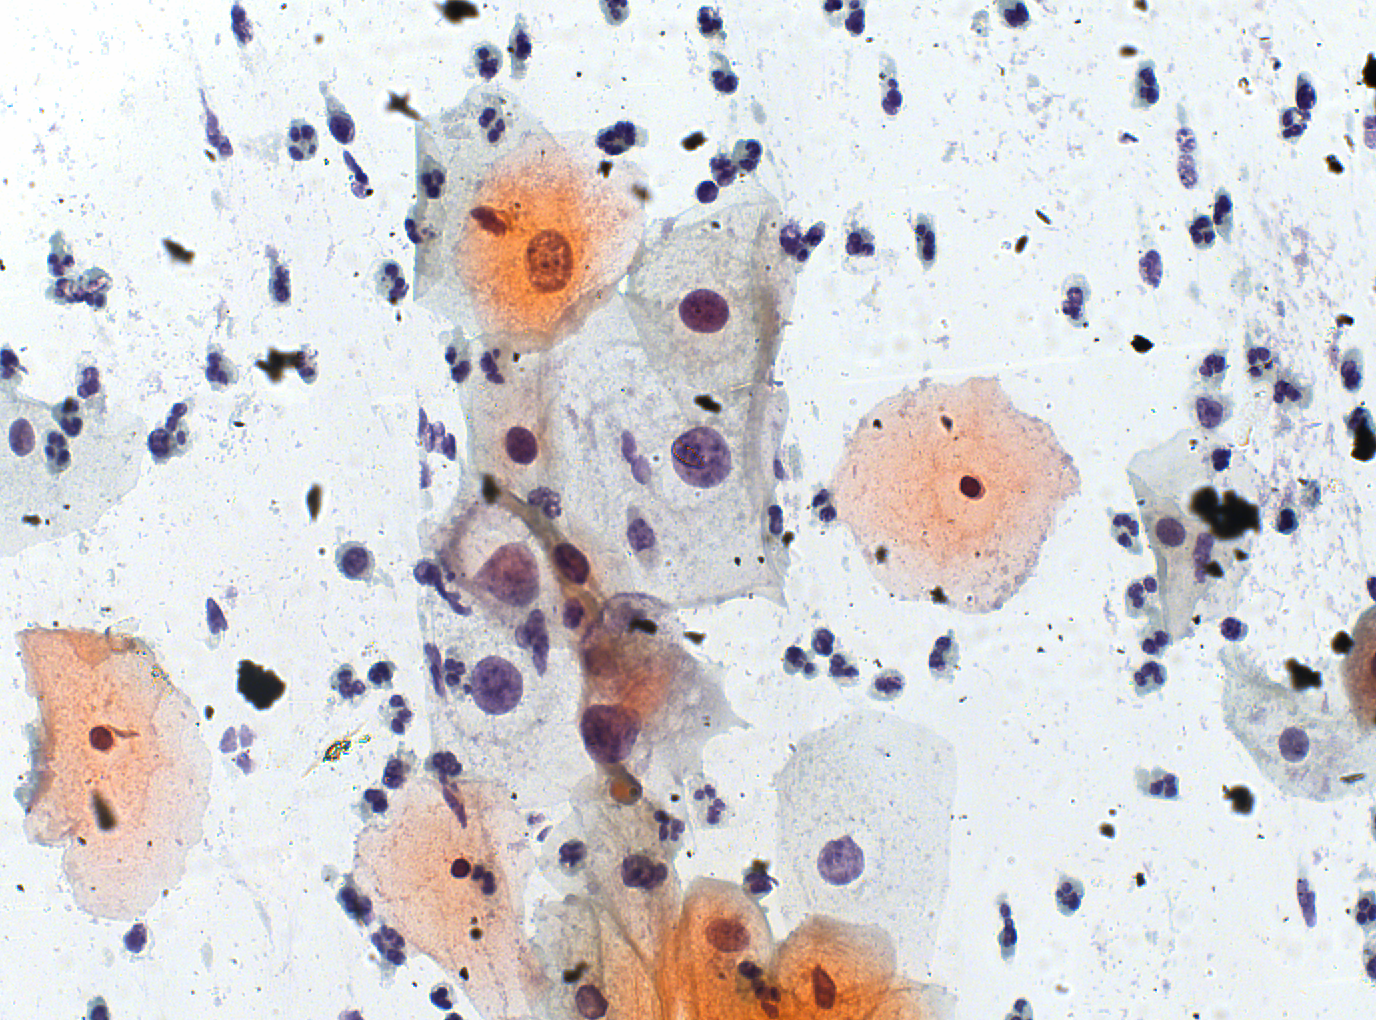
Conventional Pap smear, Papanicolaou stain, 40x objective.
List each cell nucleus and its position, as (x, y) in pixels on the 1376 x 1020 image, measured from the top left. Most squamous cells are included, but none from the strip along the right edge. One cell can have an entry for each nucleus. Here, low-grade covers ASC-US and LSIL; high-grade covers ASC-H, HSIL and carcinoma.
1. Low-grade: (552, 260)
2. Low-grade: (707, 314)
3. NILM: (527, 443)
4. Low-grade: (702, 462)
5. NILM: (974, 490)
6. NILM: (1164, 536)
7. NILM: (575, 555)
8. Low-grade: (515, 570)
9. Low-grade: (499, 681)
10. Low-grade: (610, 722)
11. NILM: (105, 735)
12. NILM: (634, 865)
13. NILM: (844, 866)
14. NILM: (463, 872)
15. NILM: (655, 874)
16. NILM: (735, 931)
17. NILM: (824, 977)
18. NILM: (593, 989)
Most severe finding listed: low-grade (ASC-US or LSIL).